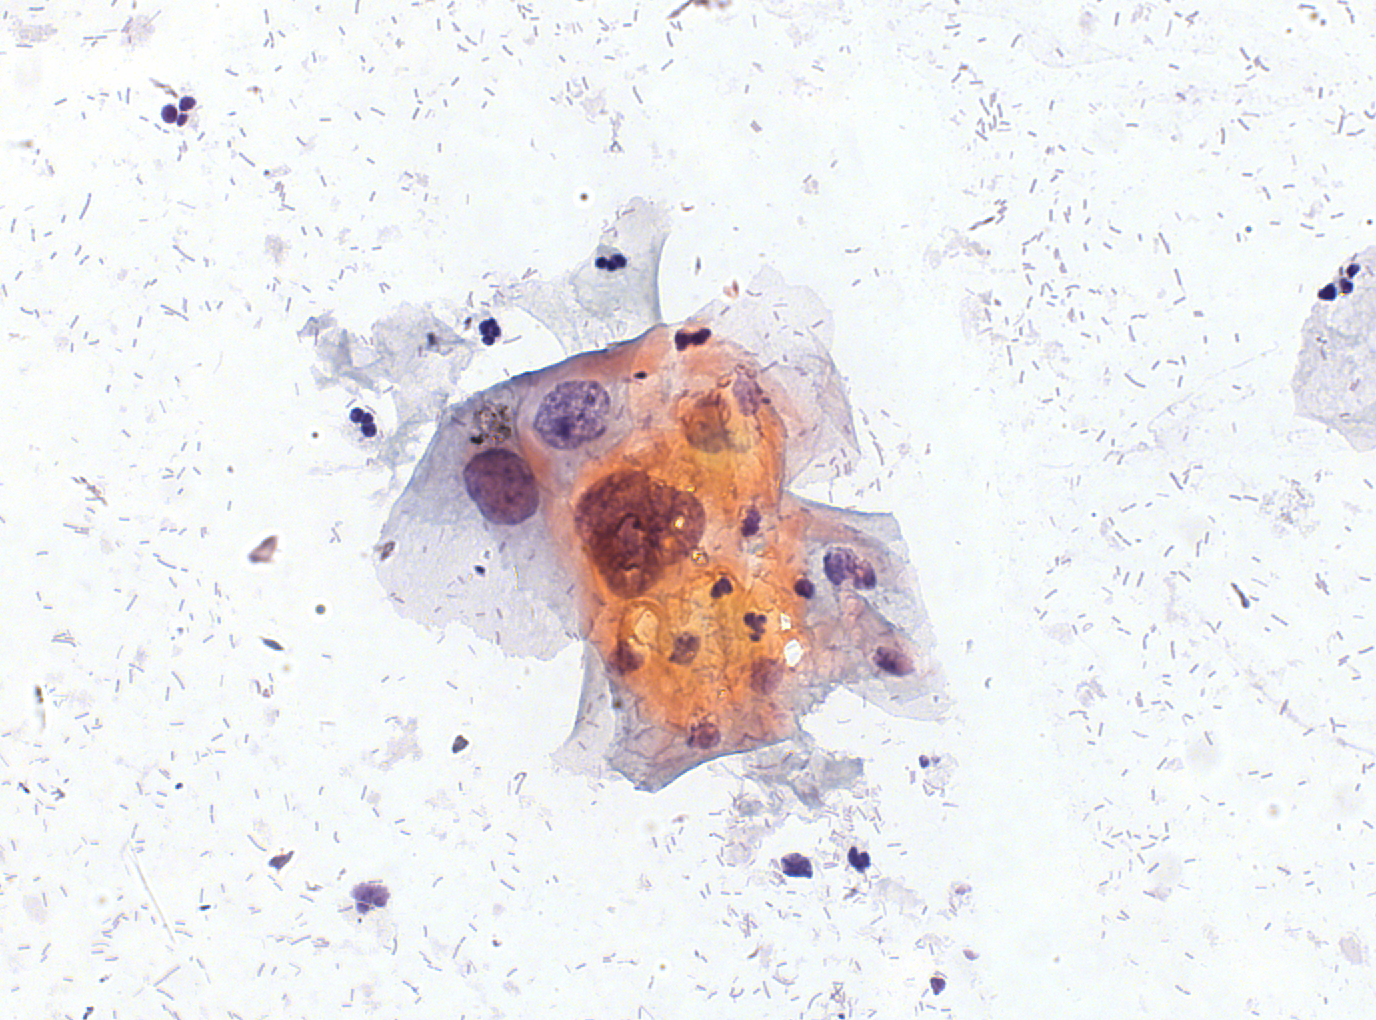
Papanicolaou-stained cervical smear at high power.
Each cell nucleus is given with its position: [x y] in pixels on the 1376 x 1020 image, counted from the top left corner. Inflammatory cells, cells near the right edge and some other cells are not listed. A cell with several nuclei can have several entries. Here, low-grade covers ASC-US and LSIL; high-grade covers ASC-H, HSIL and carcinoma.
1. Low-grade: [592 398]
2. Low-grade: [499 478]
3. Low-grade: [625 503]
4. Low-grade: [680 523]
5. Low-grade: [629 554]
6. NILM: [842 564]
7. NILM: [690 637]
8. NILM: [624 652]
9. NILM: [897 664]
10. NILM: [778 667]
11. NILM: [715 731]
Listed nuclei by grade: 6 NILM and 5 low-grade.
Most severe finding listed: low-grade (ASC-US or LSIL).